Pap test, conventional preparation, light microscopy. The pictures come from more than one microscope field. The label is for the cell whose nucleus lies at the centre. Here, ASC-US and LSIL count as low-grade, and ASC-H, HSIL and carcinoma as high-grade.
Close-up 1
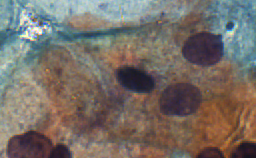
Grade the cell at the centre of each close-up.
Negative for intraepithelial lesion or malignancy (NILM).
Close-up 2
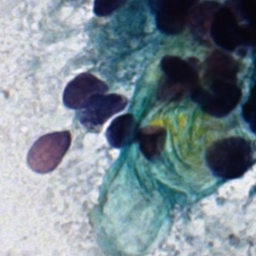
Seen here: high-grade squamous abnormality (ASC-H, HSIL or carcinoma).
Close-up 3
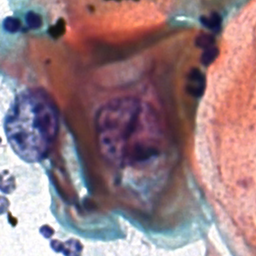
Low-grade range, ASC-US to LSIL.
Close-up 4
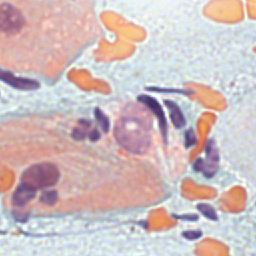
Classified as negative for intraepithelial lesion or malignancy (NILM).
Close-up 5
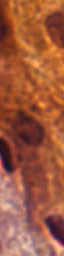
Interpretation: negative for intraepithelial lesion or malignancy (NILM).
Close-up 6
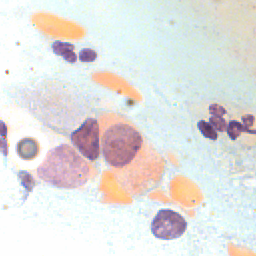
Classified as negative for intraepithelial lesion or malignancy (NILM).